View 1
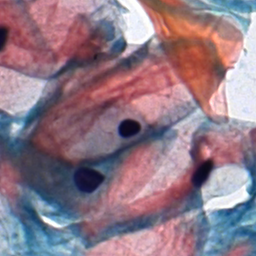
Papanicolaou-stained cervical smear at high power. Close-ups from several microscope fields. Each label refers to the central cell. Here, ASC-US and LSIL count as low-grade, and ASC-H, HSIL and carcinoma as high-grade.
Grade: negative for intraepithelial lesion or malignancy (NILM)
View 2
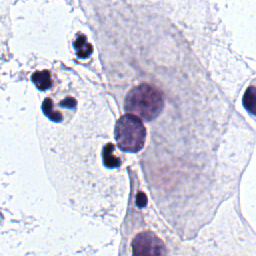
Grade: negative for intraepithelial lesion or malignancy (NILM)
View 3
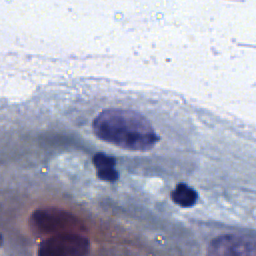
Grade: low-grade range, ASC-US to LSIL
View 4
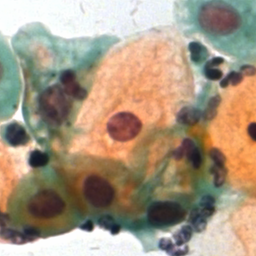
Grade: negative for intraepithelial lesion or malignancy (NILM)
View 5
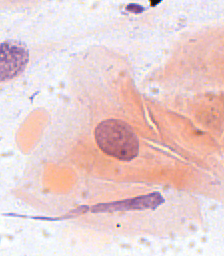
Grade: negative for intraepithelial lesion or malignancy (NILM)